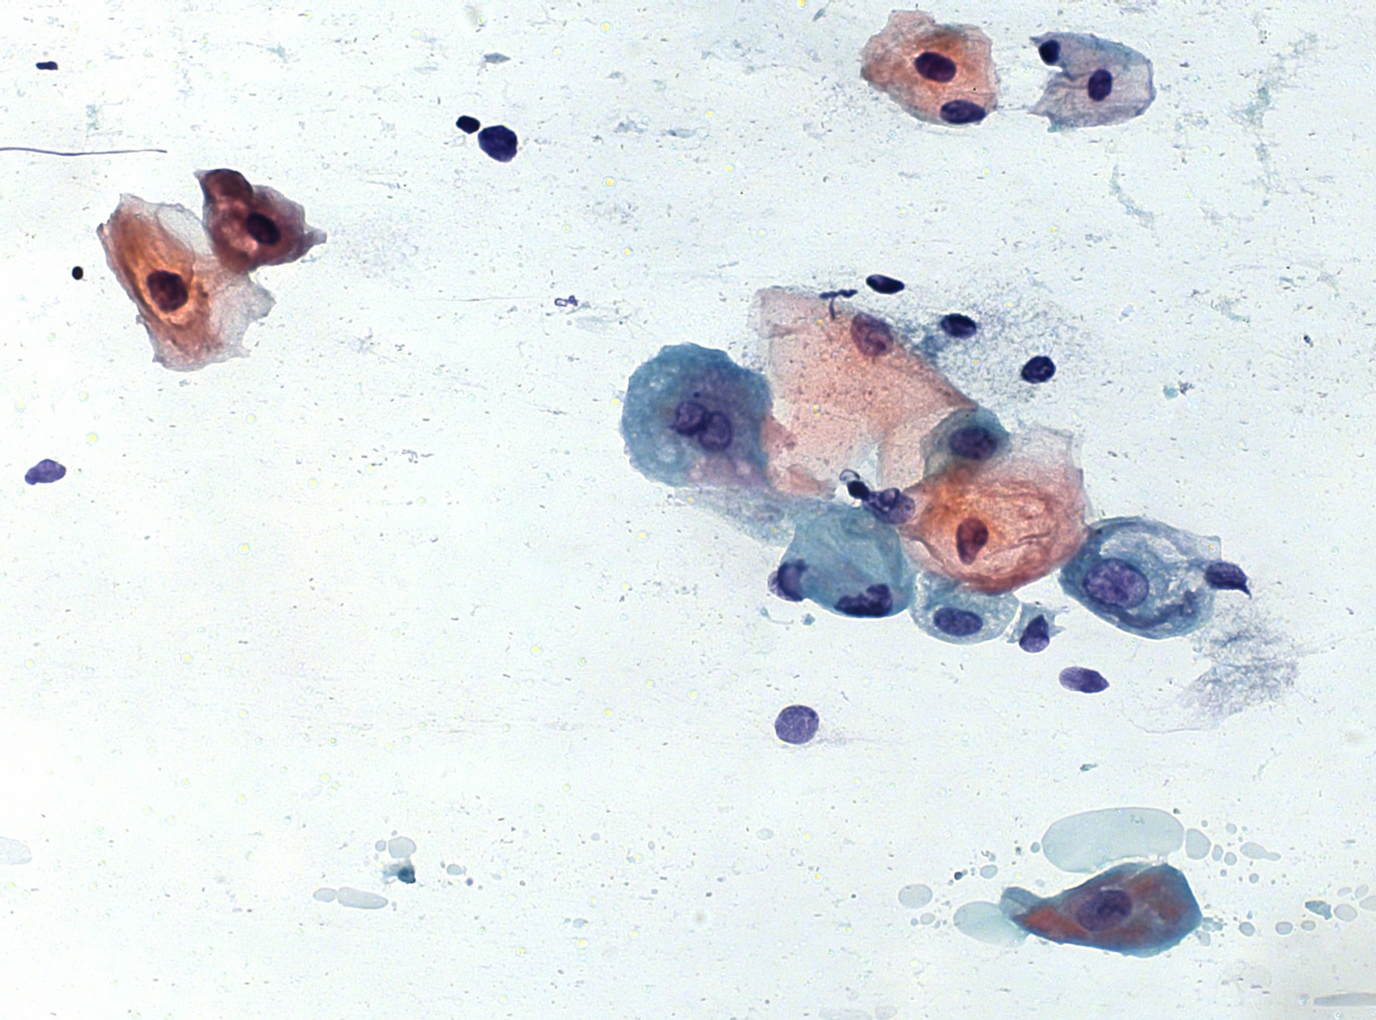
Pap test, conventional preparation, light microscopy.
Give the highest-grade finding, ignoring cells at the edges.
Low-grade (ASC-US or LSIL).
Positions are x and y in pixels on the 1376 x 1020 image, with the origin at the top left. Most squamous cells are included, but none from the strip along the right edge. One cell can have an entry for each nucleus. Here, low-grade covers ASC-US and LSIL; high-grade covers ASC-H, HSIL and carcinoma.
1. Low-grade: x=947, y=64
2. NILM: x=1098, y=89
3. Low-grade: x=262, y=230
4. Low-grade: x=170, y=285
5. NILM: x=879, y=331
6. Low-grade: x=690, y=415
7. Low-grade: x=721, y=432
8. NILM: x=972, y=442
9. Low-grade: x=965, y=533
10. Low-grade: x=1110, y=581
11. Low-grade: x=857, y=603
12. NILM: x=962, y=628
13. Low-grade: x=1103, y=911